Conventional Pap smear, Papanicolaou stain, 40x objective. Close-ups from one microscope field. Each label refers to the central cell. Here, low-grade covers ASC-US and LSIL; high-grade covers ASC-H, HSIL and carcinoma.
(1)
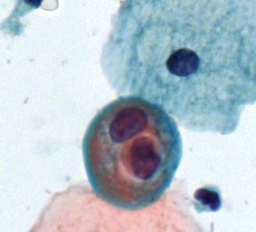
Atypical or low-grade squamous change (ASC-US or LSIL).
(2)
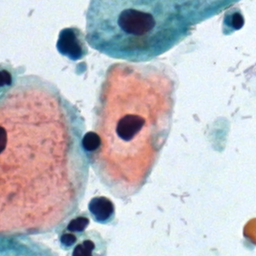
Interpretation: negative for intraepithelial lesion or malignancy (NILM).
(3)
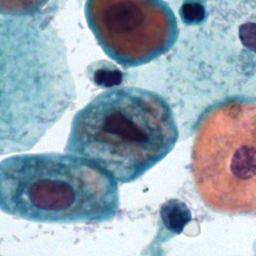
Atypical or low-grade squamous change (ASC-US or LSIL).
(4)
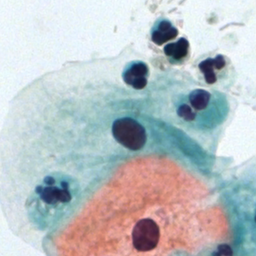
Interpretation: negative for intraepithelial lesion or malignancy (NILM).
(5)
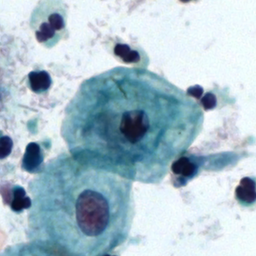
Read as negative for intraepithelial lesion or malignancy (NILM).
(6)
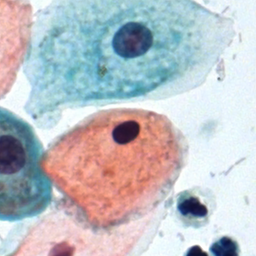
Read as negative for intraepithelial lesion or malignancy (NILM).
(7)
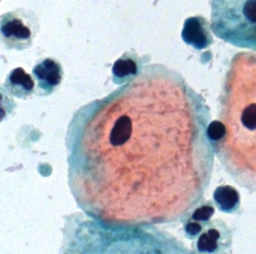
Seen here: negative for intraepithelial lesion or malignancy (NILM).
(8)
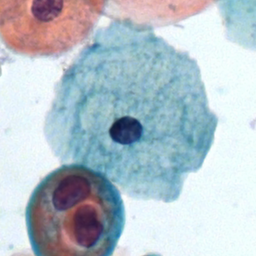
Interpretation: negative for intraepithelial lesion or malignancy (NILM).